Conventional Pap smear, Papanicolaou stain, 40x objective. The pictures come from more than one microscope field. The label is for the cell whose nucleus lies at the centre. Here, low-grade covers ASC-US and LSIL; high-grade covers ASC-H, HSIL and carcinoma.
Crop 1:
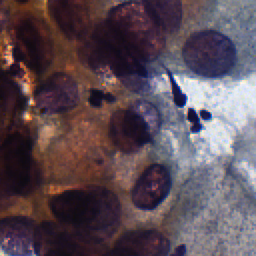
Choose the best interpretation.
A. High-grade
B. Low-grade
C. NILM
A. High-grade
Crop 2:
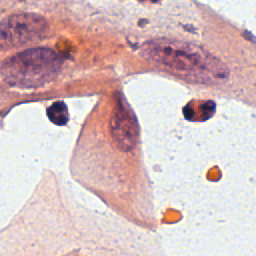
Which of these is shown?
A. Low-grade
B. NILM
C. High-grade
A. Low-grade